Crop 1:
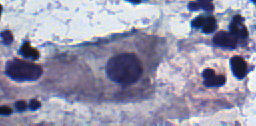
Pap test, conventional preparation, light microscopy.
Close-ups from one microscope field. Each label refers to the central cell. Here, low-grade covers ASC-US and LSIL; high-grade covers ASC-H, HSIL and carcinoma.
{"grade": "NILM"}
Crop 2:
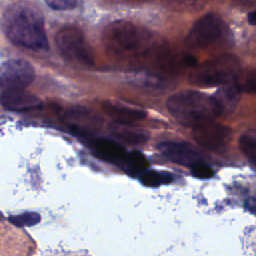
{"grade": "high-grade"}
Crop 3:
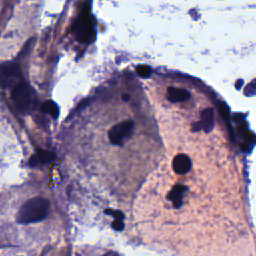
{"grade": "NILM"}
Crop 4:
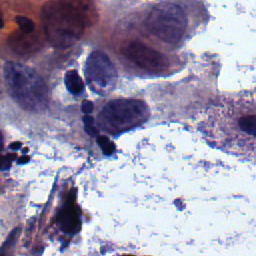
{"grade": "high-grade"}
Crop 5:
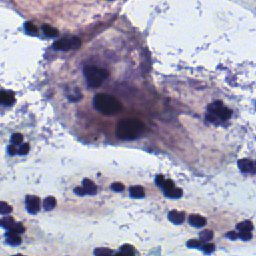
{"grade": "NILM"}
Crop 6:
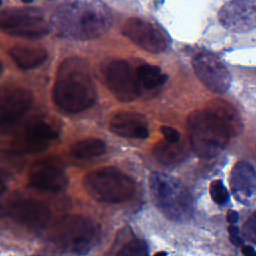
{"grade": "high-grade"}